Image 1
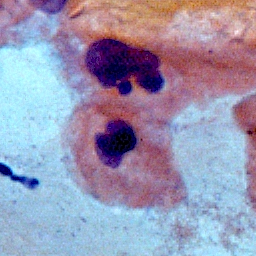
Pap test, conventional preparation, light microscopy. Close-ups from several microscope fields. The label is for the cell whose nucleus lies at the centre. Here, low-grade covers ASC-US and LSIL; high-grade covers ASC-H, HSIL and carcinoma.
Grade: atypical or low-grade squamous change (ASC-US or LSIL)
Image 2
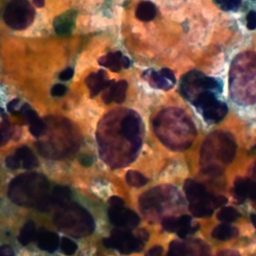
Grade: high-grade range, ASC-H to squamous cell carcinoma
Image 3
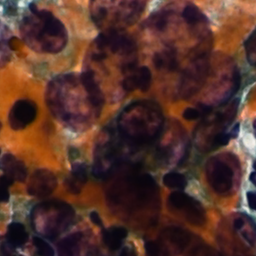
Grade: high-grade range, ASC-H to squamous cell carcinoma